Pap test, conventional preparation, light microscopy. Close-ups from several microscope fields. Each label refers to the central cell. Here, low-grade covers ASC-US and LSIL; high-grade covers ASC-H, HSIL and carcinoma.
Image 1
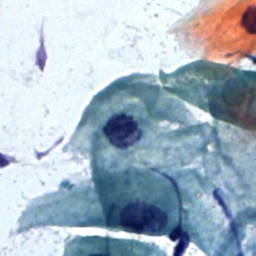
Grade: negative (NILM)
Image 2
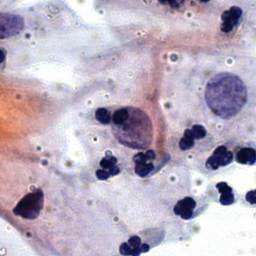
Grade: negative (NILM)
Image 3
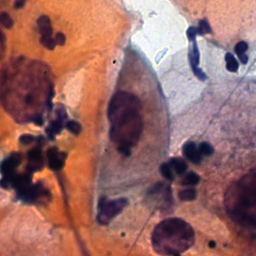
Grade: atypical or low-grade squamous change (ASC-US or LSIL)
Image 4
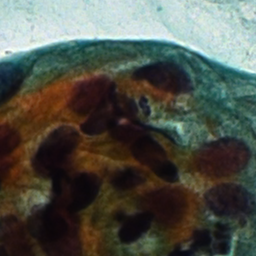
Grade: high-grade
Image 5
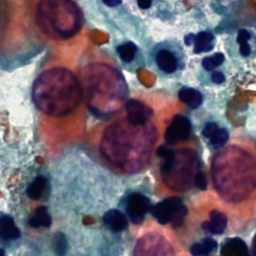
Grade: high-grade